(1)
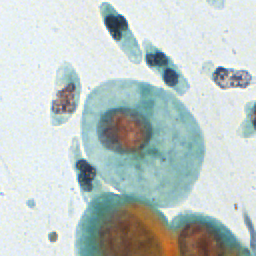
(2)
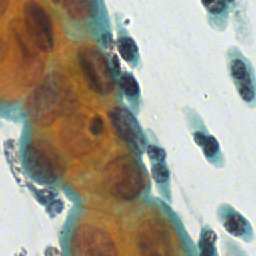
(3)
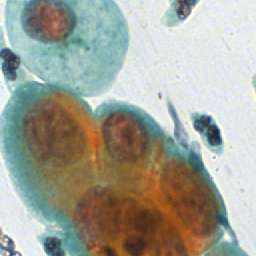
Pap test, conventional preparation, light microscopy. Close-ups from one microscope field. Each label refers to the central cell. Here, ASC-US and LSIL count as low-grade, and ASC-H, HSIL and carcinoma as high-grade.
Image 1: negative for intraepithelial lesion or malignancy (NILM)
Image 2: negative for intraepithelial lesion or malignancy (NILM)
Image 3: negative for intraepithelial lesion or malignancy (NILM)